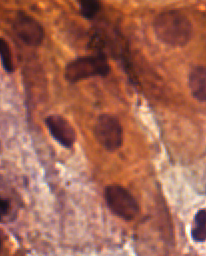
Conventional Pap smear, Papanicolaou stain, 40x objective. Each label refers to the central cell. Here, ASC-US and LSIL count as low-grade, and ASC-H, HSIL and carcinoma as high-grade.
Read as negative for intraepithelial lesion or malignancy (NILM).